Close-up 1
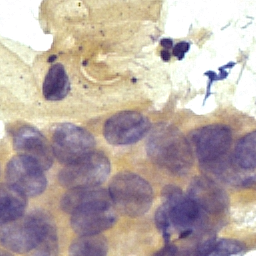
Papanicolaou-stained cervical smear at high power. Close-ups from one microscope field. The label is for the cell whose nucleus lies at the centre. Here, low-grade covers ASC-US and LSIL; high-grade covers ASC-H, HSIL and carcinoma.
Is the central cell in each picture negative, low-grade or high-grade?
Classified as negative for intraepithelial lesion or malignancy (NILM).
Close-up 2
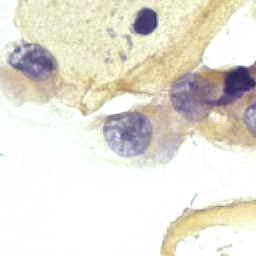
Classified as negative for intraepithelial lesion or malignancy (NILM).
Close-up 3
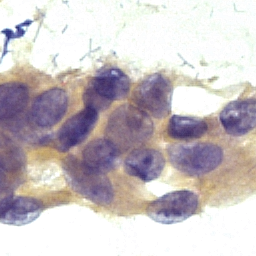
Negative for intraepithelial lesion or malignancy (NILM).
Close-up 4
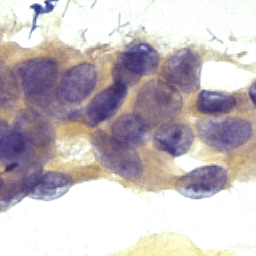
Negative for intraepithelial lesion or malignancy (NILM).